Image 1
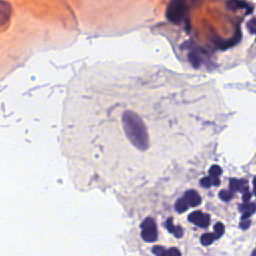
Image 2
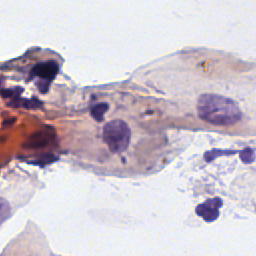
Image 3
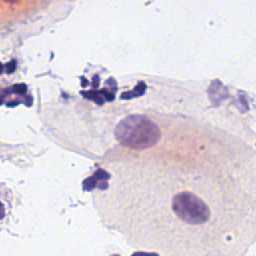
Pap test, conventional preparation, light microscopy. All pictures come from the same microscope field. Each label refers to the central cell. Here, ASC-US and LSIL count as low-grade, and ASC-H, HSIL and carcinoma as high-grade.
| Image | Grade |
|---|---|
| 1 | negative (NILM) |
| 2 | negative (NILM) |
| 3 | negative (NILM) |